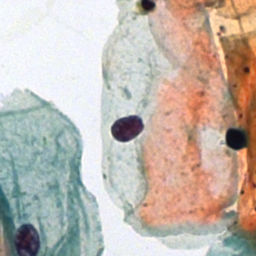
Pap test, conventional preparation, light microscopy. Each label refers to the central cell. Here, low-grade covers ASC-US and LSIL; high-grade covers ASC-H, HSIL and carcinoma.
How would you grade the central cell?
Read as negative for intraepithelial lesion or malignancy (NILM).